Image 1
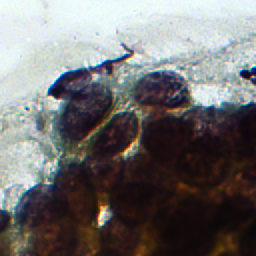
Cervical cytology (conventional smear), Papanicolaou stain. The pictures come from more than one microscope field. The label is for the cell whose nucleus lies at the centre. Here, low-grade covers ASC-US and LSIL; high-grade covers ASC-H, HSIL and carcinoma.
High-grade (ASC-H or worse).
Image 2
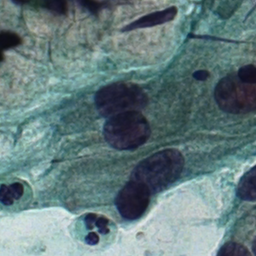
Low-grade (ASC-US or LSIL).
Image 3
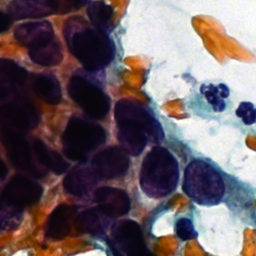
Interpretation: high-grade (ASC-H or worse).
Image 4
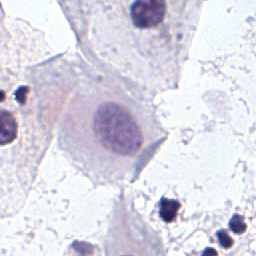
Negative for intraepithelial lesion or malignancy (NILM).
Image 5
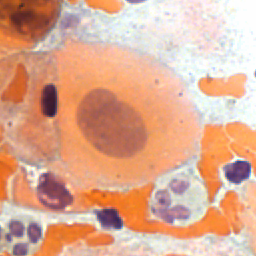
Read as low-grade (ASC-US or LSIL).